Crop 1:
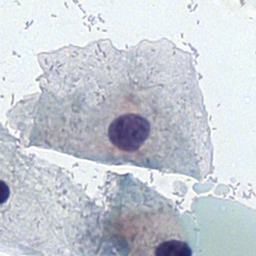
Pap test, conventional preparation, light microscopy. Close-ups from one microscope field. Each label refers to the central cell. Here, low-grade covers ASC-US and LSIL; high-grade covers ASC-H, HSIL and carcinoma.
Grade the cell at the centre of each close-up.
Interpretation: negative for intraepithelial lesion or malignancy (NILM).
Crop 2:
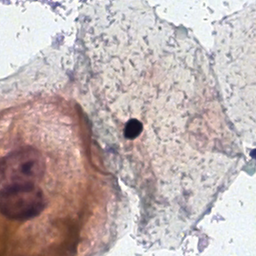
Classified as negative for intraepithelial lesion or malignancy (NILM).
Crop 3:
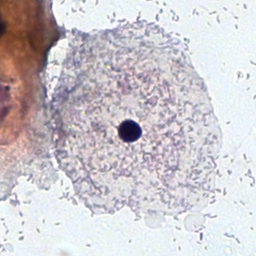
Negative for intraepithelial lesion or malignancy (NILM).
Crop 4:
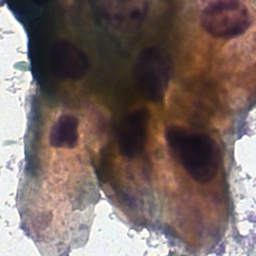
Seen here: atypical or low-grade squamous change (ASC-US or LSIL).
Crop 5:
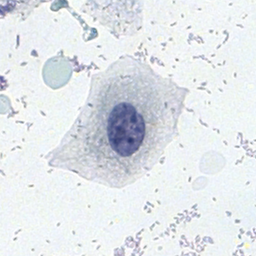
Seen here: atypical or low-grade squamous change (ASC-US or LSIL).